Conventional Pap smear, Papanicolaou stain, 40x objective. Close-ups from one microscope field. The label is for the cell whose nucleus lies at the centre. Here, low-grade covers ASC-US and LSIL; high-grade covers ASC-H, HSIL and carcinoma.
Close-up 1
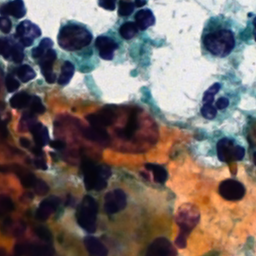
Read as high-grade squamous abnormality (ASC-H, HSIL or carcinoma).
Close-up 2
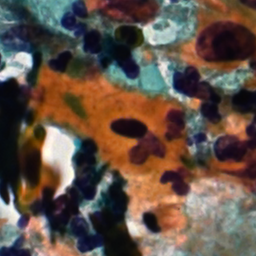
Low-grade range, ASC-US to LSIL.
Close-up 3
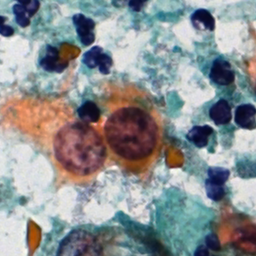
Classified as high-grade squamous abnormality (ASC-H, HSIL or carcinoma).
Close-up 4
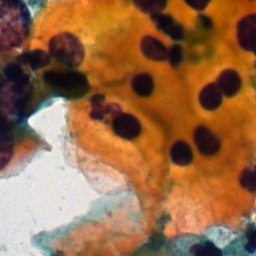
Low-grade range, ASC-US to LSIL.